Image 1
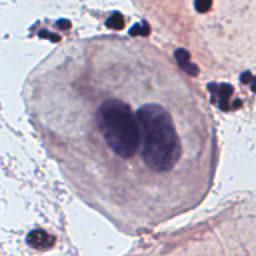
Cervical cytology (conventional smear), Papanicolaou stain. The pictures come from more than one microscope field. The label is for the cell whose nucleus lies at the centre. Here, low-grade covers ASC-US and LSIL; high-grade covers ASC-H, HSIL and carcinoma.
Seen here: atypical or low-grade squamous change (ASC-US or LSIL).
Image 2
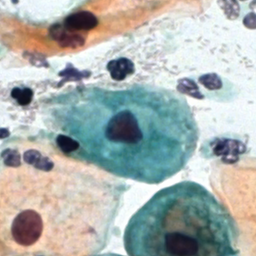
Classified as negative (NILM).
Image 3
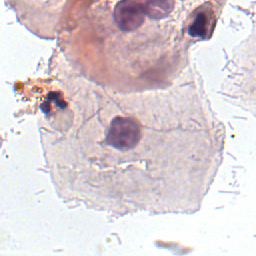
Seen here: negative (NILM).
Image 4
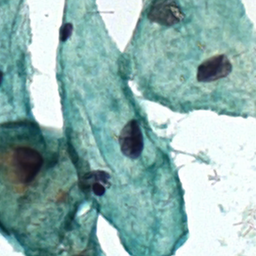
Seen here: negative (NILM).
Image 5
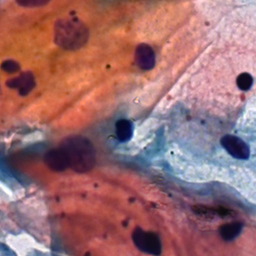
Seen here: negative (NILM).